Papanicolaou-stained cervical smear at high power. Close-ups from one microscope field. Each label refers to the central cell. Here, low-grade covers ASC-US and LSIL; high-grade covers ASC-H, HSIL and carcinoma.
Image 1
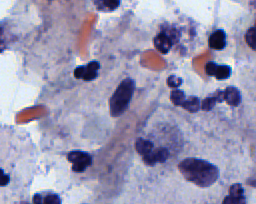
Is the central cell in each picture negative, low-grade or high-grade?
Negative (NILM).
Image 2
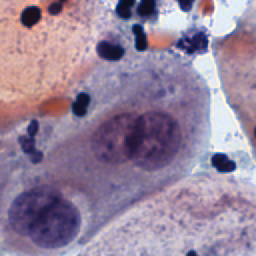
Classified as low-grade (ASC-US or LSIL).
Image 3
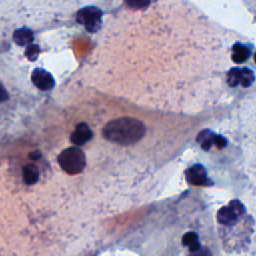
Interpretation: negative (NILM).